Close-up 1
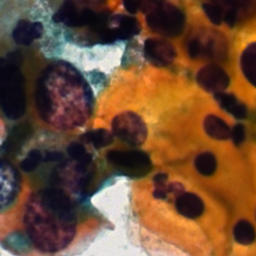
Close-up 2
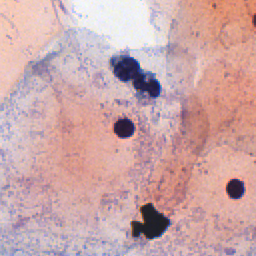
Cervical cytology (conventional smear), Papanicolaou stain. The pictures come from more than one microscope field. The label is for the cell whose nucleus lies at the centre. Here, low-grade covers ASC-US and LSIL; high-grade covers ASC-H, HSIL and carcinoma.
Close-up 1: low-grade range, ASC-US to LSIL
Close-up 2: NILM